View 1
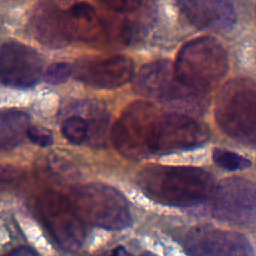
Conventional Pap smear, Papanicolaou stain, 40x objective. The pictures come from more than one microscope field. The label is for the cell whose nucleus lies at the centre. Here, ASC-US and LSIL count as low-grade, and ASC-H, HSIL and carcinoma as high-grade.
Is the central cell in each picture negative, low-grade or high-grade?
Read as high-grade range, ASC-H to squamous cell carcinoma.
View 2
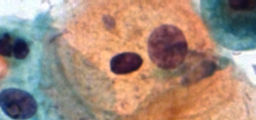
Read as negative for intraepithelial lesion or malignancy (NILM).